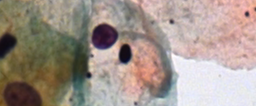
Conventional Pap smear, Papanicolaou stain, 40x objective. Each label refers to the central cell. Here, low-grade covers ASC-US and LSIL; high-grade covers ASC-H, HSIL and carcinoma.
NILM.